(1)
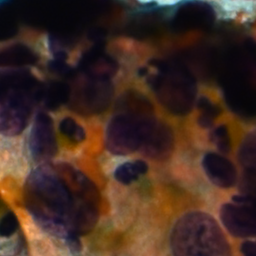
Cervical cytology (conventional smear), Papanicolaou stain.
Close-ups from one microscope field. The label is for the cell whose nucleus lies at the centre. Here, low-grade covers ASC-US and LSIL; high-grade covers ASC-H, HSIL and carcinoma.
{"grade": "high-grade"}
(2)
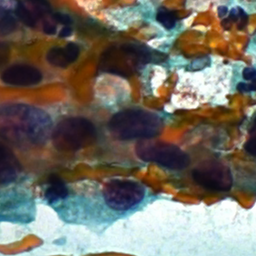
{"grade": "high-grade"}
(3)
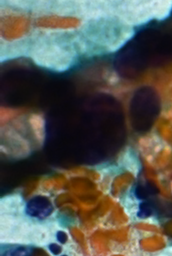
{"grade": "high-grade"}
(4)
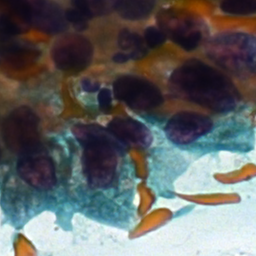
{"grade": "high-grade"}
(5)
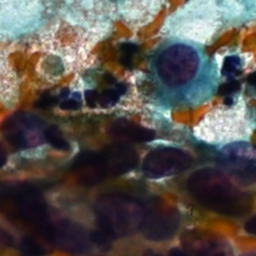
{"grade": "high-grade"}